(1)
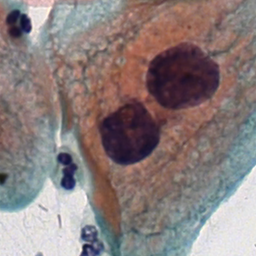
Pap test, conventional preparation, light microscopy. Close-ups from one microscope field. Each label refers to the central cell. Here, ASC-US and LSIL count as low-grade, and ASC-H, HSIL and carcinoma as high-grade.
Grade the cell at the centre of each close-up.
Seen here: low-grade.
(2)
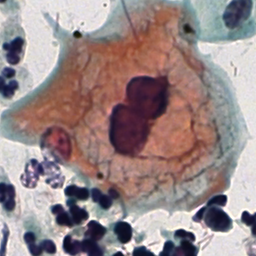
Interpretation: low-grade.
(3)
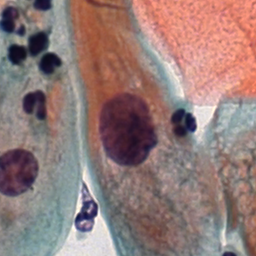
Low-grade.
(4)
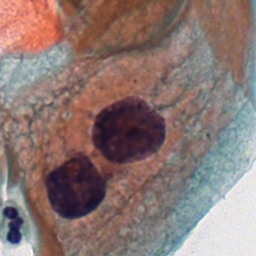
Interpretation: low-grade.